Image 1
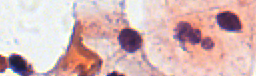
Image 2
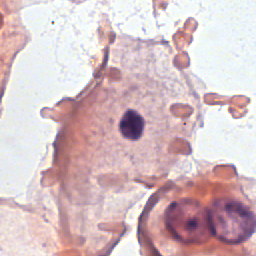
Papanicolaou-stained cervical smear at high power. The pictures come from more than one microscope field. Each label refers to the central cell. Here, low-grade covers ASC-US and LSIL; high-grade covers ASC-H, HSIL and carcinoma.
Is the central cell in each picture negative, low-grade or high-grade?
Image 1: negative for intraepithelial lesion or malignancy (NILM)
Image 2: negative for intraepithelial lesion or malignancy (NILM)